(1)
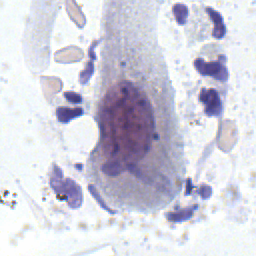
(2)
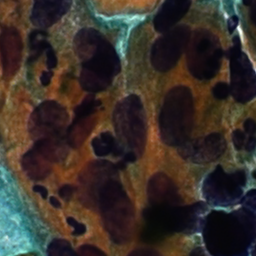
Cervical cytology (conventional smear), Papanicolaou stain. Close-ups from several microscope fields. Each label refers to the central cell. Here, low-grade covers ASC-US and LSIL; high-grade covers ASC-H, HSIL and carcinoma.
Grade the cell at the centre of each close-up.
Image 1: low-grade (ASC-US or LSIL)
Image 2: high-grade